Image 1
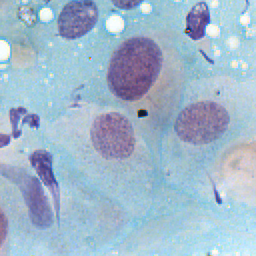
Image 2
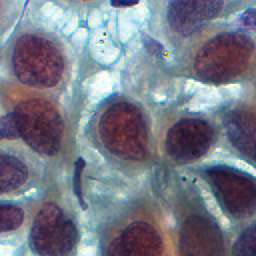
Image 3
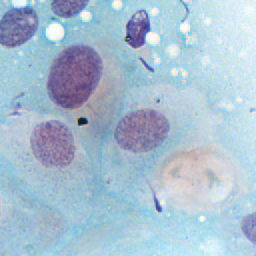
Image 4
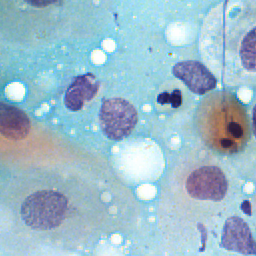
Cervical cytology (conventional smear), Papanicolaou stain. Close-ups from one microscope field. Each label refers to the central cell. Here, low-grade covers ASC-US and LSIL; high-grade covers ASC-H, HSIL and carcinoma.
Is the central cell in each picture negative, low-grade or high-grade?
Image 1: negative (NILM)
Image 2: high-grade range, ASC-H to squamous cell carcinoma
Image 3: negative (NILM)
Image 4: negative (NILM)